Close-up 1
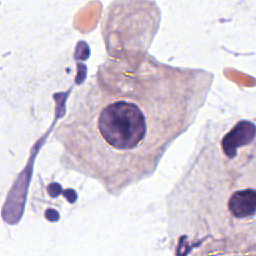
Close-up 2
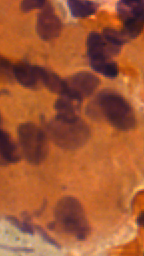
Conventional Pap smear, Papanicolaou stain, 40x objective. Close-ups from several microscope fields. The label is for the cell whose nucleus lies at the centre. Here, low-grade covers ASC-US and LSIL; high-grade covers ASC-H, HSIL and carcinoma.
{"close-up_1": "low-grade", "close-up_2": "NILM"}